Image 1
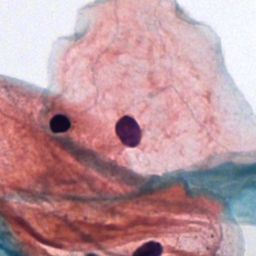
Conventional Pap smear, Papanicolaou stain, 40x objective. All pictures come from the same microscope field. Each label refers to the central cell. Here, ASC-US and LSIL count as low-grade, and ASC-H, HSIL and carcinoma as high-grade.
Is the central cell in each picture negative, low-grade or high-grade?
Interpretation: negative for intraepithelial lesion or malignancy (NILM).
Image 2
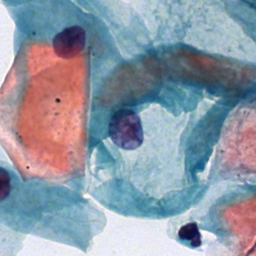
Negative for intraepithelial lesion or malignancy (NILM).
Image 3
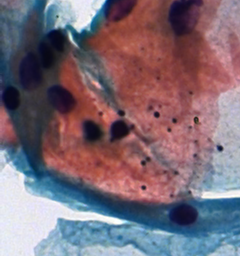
Negative for intraepithelial lesion or malignancy (NILM).
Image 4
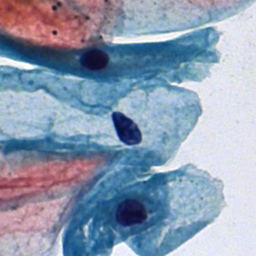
Interpretation: negative for intraepithelial lesion or malignancy (NILM).